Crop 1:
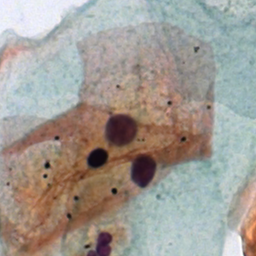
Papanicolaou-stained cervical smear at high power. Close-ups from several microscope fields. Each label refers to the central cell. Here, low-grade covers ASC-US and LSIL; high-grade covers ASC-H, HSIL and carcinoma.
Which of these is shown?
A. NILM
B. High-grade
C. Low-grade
A. NILM
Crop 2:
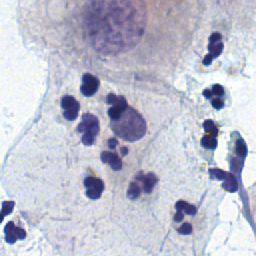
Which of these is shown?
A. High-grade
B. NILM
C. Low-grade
B. NILM
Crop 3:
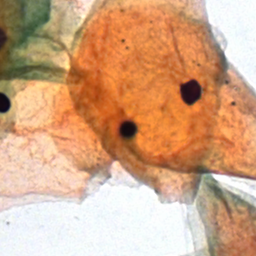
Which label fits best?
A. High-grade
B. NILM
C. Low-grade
B. NILM